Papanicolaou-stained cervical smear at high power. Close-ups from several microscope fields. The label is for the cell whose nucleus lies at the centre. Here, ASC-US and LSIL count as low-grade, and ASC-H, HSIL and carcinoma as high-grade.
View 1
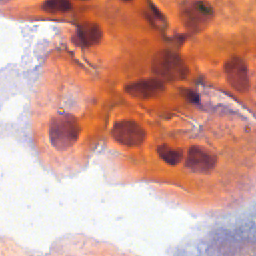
Interpretation: negative (NILM).
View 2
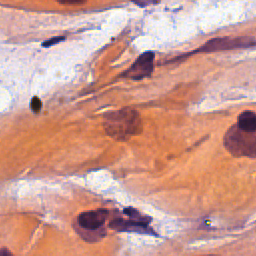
Read as negative (NILM).
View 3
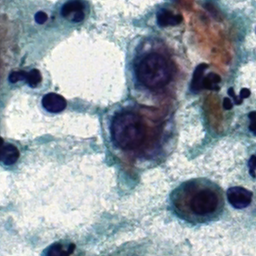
Seen here: high-grade squamous abnormality (ASC-H, HSIL or carcinoma).
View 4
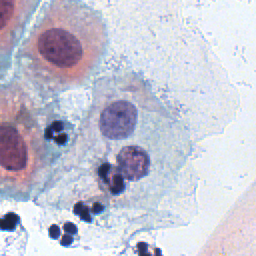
Read as negative (NILM).
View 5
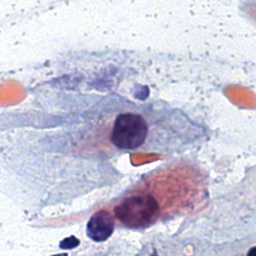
Interpretation: negative (NILM).